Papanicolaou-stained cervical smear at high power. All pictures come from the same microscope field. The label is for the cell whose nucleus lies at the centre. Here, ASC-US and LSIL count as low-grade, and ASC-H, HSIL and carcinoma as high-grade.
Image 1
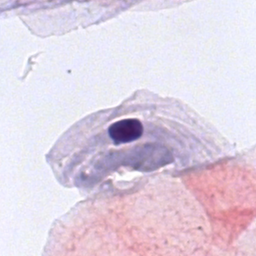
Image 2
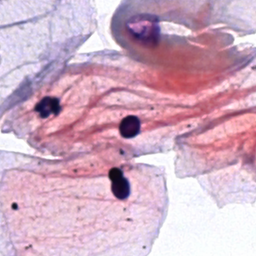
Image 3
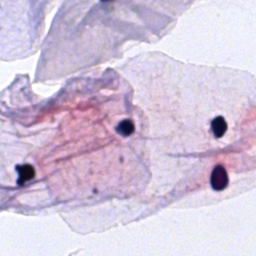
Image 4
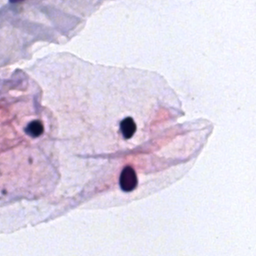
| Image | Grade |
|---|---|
| 1 | NILM |
| 2 | NILM |
| 3 | NILM |
| 4 | NILM |